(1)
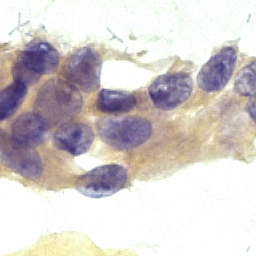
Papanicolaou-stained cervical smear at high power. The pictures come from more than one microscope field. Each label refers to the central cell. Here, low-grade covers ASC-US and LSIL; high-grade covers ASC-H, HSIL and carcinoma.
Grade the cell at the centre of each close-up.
Classified as negative (NILM).
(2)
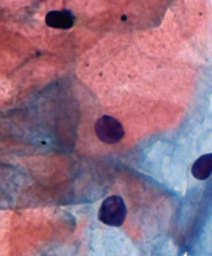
Seen here: negative (NILM).